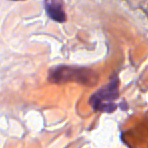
Pap test, conventional preparation, light microscopy.
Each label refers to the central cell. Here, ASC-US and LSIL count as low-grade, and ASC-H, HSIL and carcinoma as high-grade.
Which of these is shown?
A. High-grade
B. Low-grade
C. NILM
C. NILM